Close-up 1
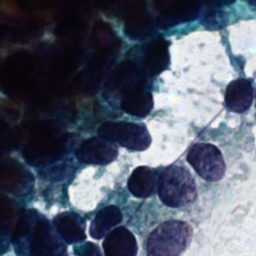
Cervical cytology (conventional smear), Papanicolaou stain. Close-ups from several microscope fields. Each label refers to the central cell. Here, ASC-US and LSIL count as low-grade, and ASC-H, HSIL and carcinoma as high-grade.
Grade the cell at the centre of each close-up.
Interpretation: high-grade (ASC-H or worse).
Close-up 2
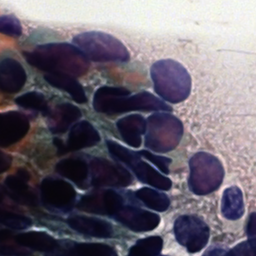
High-grade (ASC-H or worse).
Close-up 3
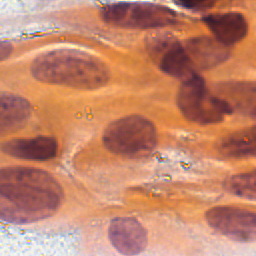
Interpretation: atypical or low-grade squamous change (ASC-US or LSIL).
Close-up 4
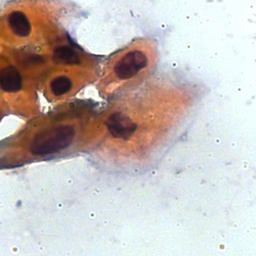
Read as atypical or low-grade squamous change (ASC-US or LSIL).
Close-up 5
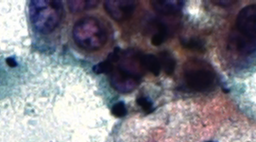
High-grade (ASC-H or worse).
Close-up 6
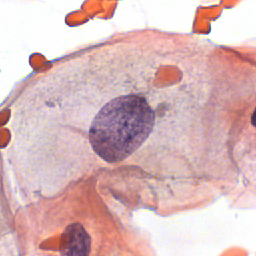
Interpretation: atypical or low-grade squamous change (ASC-US or LSIL).
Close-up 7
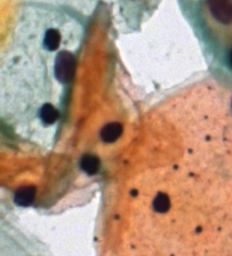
Classified as NILM.
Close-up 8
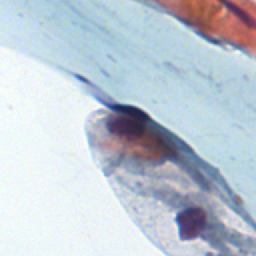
Interpretation: NILM.